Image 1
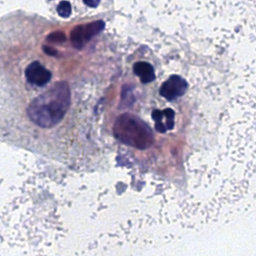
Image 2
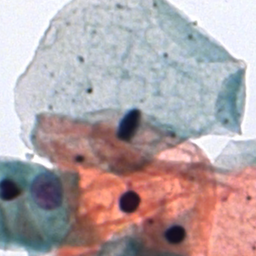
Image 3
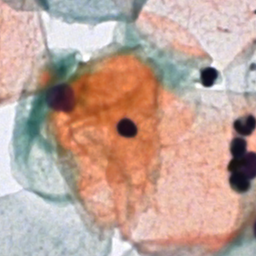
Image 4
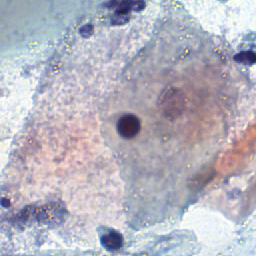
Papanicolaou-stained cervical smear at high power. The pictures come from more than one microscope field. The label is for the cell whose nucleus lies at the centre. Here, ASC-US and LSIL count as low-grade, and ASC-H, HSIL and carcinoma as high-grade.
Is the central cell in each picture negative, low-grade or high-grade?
Image 1: NILM
Image 2: NILM
Image 3: NILM
Image 4: NILM